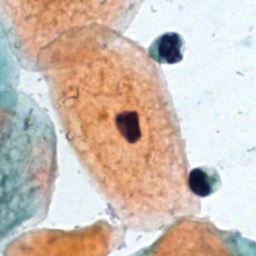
Cervical cytology (conventional smear), Papanicolaou stain.
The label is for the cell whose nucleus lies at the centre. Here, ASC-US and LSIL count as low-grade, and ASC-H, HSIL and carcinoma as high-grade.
Read as negative (NILM).